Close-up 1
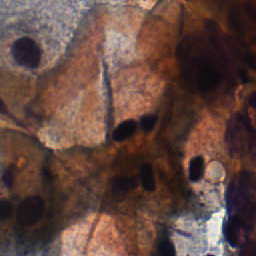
Cervical cytology (conventional smear), Papanicolaou stain.
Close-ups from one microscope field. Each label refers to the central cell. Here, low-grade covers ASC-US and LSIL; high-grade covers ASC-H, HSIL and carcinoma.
{"grade": "NILM"}
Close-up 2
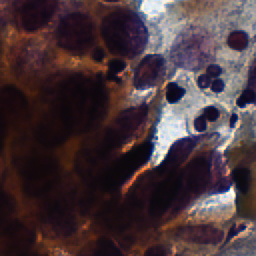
{"grade": "high-grade"}